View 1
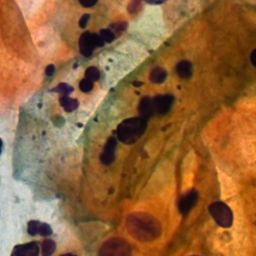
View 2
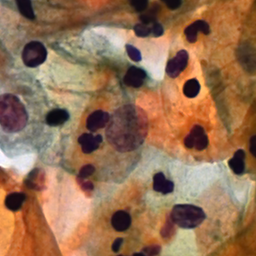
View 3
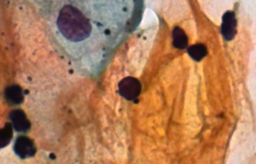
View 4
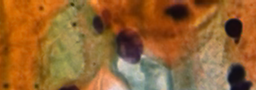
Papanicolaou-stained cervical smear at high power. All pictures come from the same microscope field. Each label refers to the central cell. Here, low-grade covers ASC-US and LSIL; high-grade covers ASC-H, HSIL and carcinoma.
View 1: NILM
View 2: NILM
View 3: NILM
View 4: NILM